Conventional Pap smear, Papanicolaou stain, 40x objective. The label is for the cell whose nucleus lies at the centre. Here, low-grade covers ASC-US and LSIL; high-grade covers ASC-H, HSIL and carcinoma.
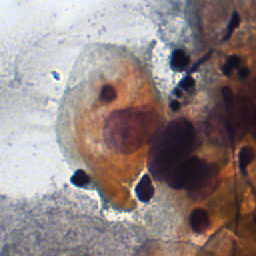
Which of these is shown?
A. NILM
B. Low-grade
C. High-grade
B. Low-grade